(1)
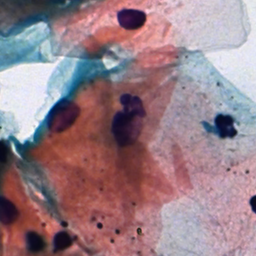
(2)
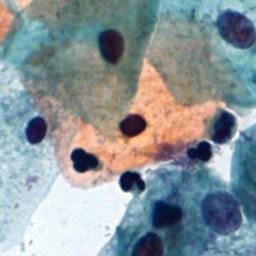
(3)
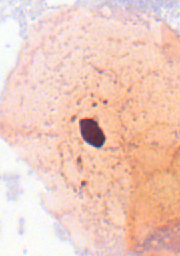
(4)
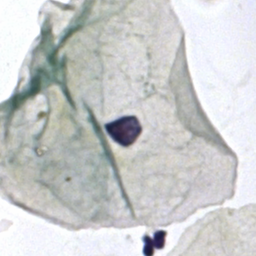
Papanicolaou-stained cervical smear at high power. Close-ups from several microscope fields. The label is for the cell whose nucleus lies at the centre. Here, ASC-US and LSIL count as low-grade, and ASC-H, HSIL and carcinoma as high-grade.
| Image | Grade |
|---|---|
| 1 | negative (NILM) |
| 2 | negative (NILM) |
| 3 | negative (NILM) |
| 4 | negative (NILM) |